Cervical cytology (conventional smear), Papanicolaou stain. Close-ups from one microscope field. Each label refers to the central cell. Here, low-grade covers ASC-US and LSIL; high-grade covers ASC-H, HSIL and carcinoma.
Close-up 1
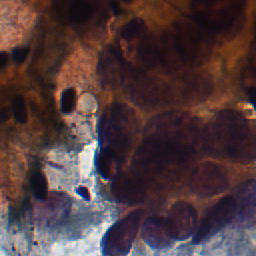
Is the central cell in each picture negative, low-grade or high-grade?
Classified as high-grade (ASC-H or worse).
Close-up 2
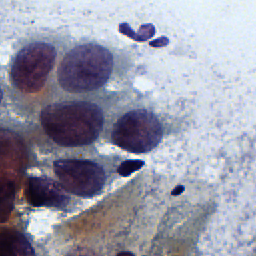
Read as high-grade (ASC-H or worse).
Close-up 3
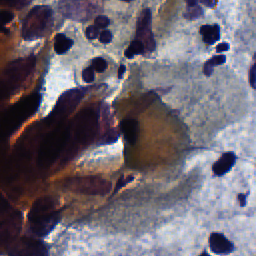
Read as negative for intraepithelial lesion or malignancy (NILM).